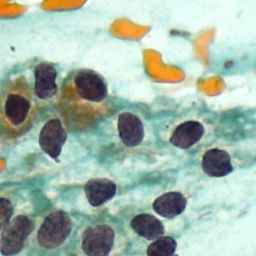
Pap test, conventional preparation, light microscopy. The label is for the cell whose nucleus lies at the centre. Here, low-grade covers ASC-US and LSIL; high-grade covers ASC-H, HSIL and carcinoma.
Interpretation: negative (NILM).